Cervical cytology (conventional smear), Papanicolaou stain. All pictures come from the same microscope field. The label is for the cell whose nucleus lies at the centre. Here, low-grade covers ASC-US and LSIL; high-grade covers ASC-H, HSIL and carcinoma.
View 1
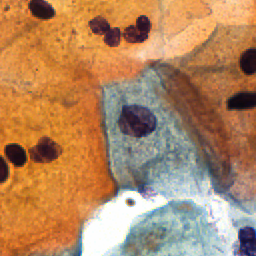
Grade: negative for intraepithelial lesion or malignancy (NILM)
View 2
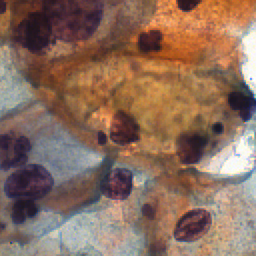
Grade: negative for intraepithelial lesion or malignancy (NILM)
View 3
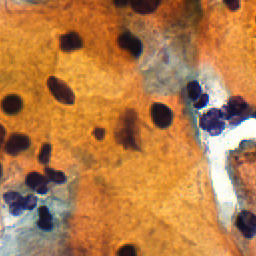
Grade: negative for intraepithelial lesion or malignancy (NILM)